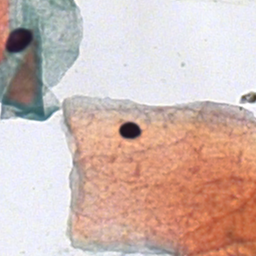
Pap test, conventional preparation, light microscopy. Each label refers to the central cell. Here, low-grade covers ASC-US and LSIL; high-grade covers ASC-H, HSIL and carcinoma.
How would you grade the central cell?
NILM.